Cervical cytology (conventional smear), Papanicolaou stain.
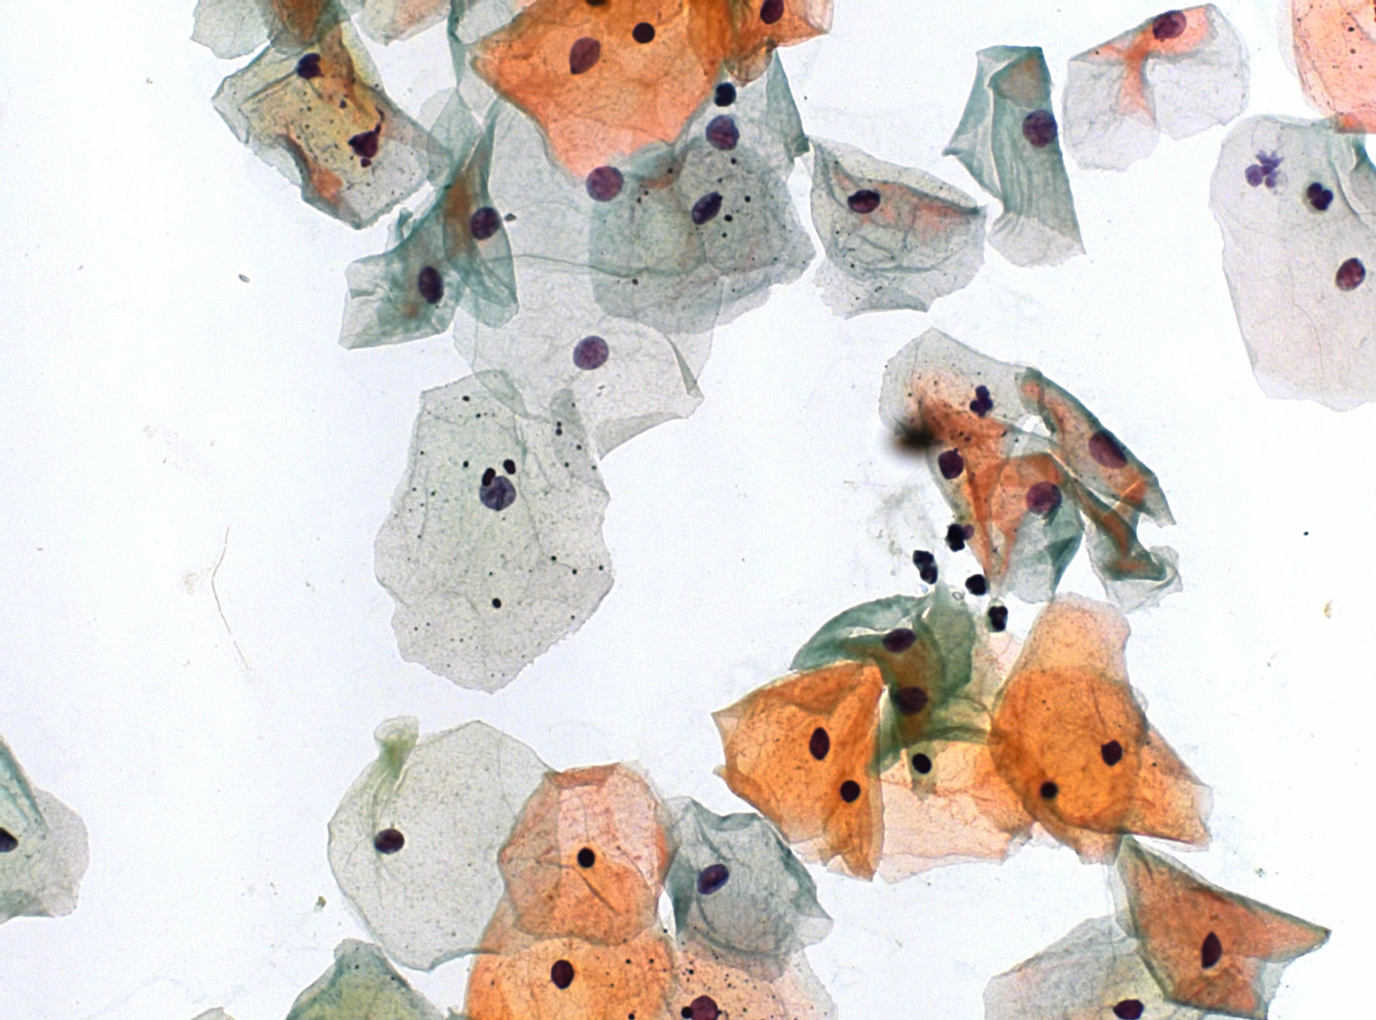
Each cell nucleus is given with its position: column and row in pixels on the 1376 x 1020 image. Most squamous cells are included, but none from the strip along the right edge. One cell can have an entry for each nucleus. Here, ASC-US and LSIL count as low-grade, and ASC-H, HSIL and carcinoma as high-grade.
Negative (NILM): column 776, row 5; column 1173, row 25; column 648, row 30; column 583, row 54; column 311, row 60; column 1039, row 128; column 727, row 131; column 367, row 141; column 607, row 183; column 864, row 202; column 709, row 206; column 486, row 220; column 433, row 284; column 590, row 355; column 1113, row 448; column 953, row 467; column 501, row 494; column 1045, row 497; column 900, row 634; column 914, row 700; column 821, row 742; column 1112, row 751; column 923, row 764; column 851, row 787; column 1049, row 789; column 4, row 840; column 389, row 843; column 585, row 858; column 717, row 878; column 1213, row 952; column 562, row 972; column 1130, row 1007; column 704, row 1014
Most severe finding listed: negative for intraepithelial lesion or malignancy (NILM).